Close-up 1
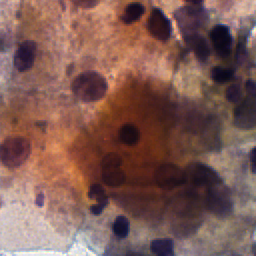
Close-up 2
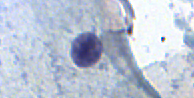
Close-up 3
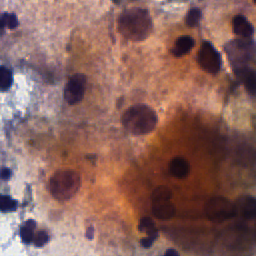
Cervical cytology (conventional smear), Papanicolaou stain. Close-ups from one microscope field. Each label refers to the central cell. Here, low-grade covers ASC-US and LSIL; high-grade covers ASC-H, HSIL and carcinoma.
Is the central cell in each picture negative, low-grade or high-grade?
Close-up 1: NILM
Close-up 2: NILM
Close-up 3: NILM